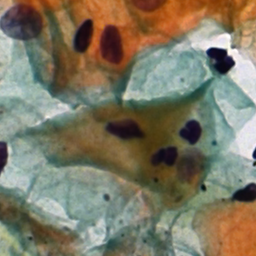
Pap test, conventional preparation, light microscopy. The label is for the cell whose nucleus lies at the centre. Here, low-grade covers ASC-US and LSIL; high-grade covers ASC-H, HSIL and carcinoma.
Interpretation: negative for intraepithelial lesion or malignancy (NILM).